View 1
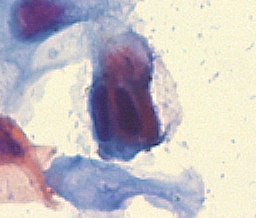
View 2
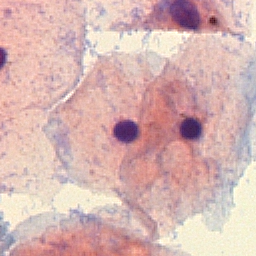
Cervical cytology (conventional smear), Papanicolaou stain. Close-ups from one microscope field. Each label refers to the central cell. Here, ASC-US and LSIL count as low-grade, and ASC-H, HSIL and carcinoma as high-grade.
View 1: low-grade (ASC-US or LSIL)
View 2: negative for intraepithelial lesion or malignancy (NILM)